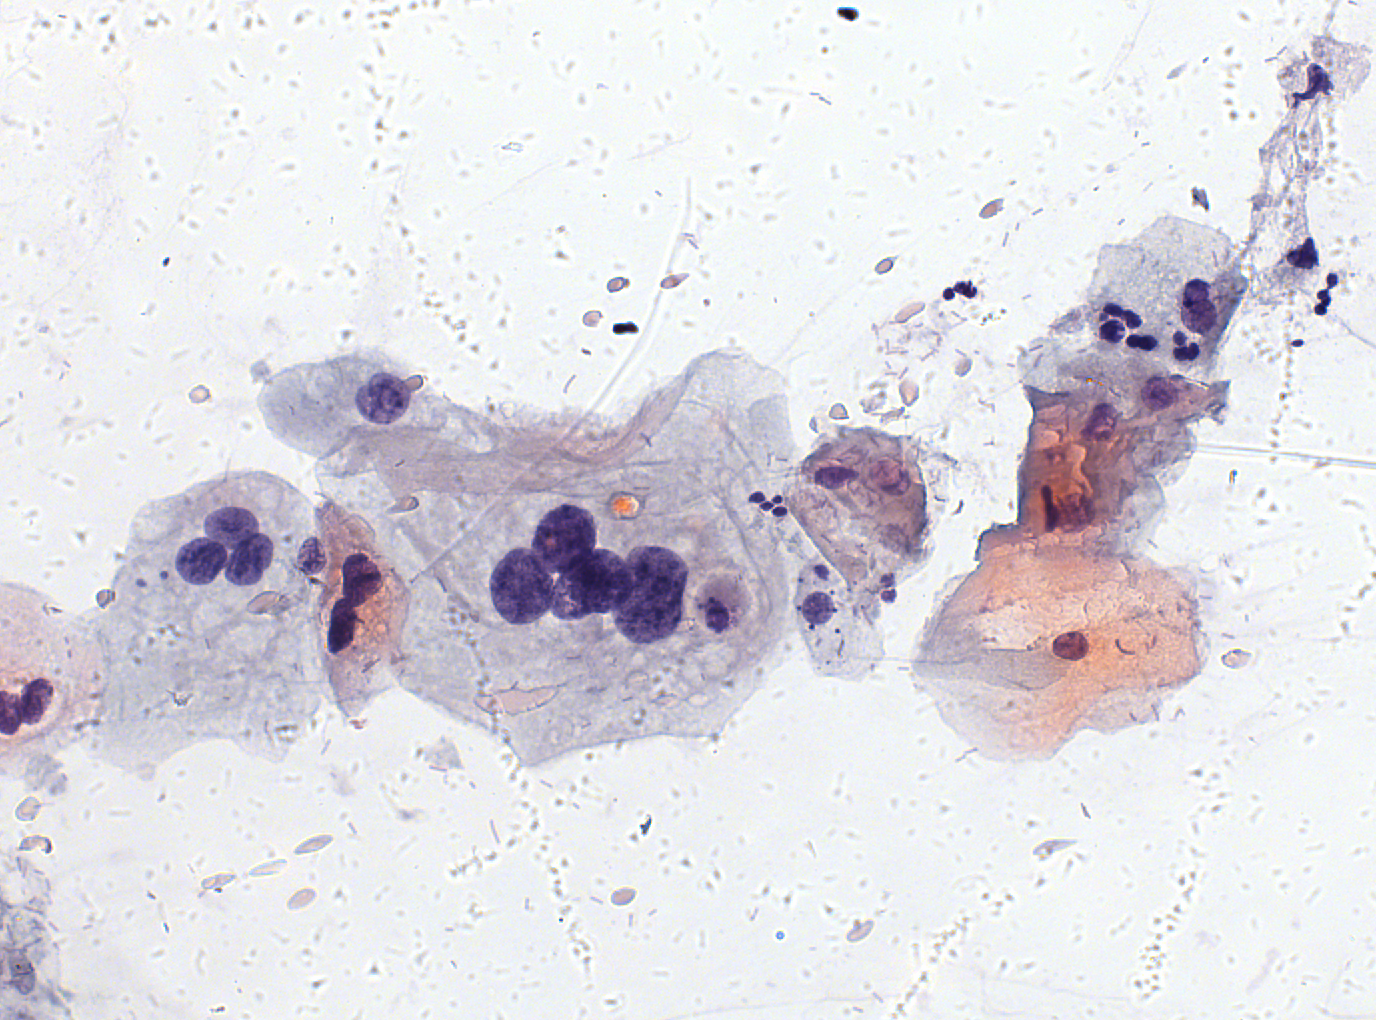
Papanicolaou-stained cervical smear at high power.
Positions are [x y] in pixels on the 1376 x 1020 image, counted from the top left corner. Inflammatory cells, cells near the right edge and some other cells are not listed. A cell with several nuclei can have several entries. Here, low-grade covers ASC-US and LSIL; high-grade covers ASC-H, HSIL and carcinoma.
- [1203 287]: NILM
- [1200 313]: NILM
- [1148 392]: NILM
- [387 394]: low-grade
- [1093 413]: NILM
- [832 475]: NILM
- [1085 512]: NILM
- [574 531]: low-grade
- [244 537]: low-grade
- [257 552]: low-grade
- [210 559]: low-grade
- [597 565]: low-grade
- [667 575]: low-grade
- [355 577]: low-grade
- [522 585]: low-grade
- [823 607]: NILM
- [645 609]: low-grade
- [350 627]: low-grade
- [1078 646]: NILM
- [43 697]: low-grade
Listed nuclei by grade: 12 low-grade and 8 NILM.
Highest grade among these cells: low-grade range, ASC-US to LSIL.